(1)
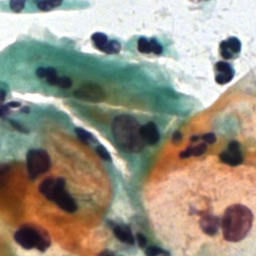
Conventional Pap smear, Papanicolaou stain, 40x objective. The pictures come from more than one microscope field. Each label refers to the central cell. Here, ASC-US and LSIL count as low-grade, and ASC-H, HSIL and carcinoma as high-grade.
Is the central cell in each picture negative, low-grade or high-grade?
Seen here: NILM.
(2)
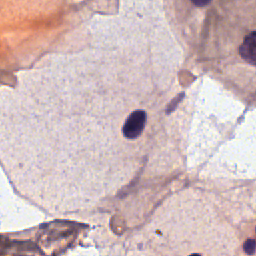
Seen here: NILM.
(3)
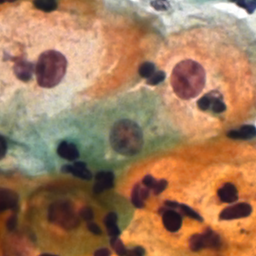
Seen here: NILM.
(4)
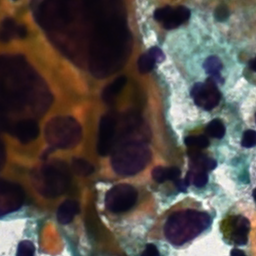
Seen here: high-grade.
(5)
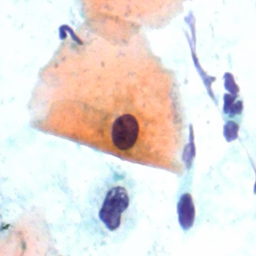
Interpretation: NILM.
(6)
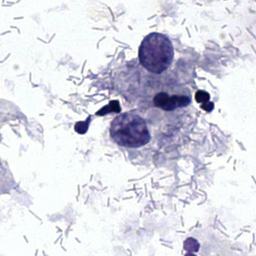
Read as NILM.